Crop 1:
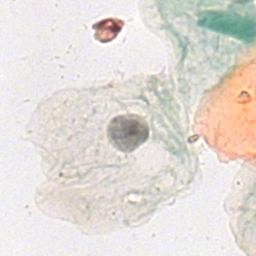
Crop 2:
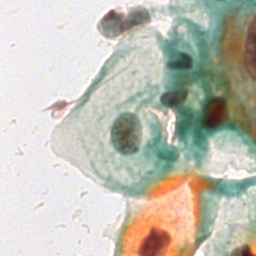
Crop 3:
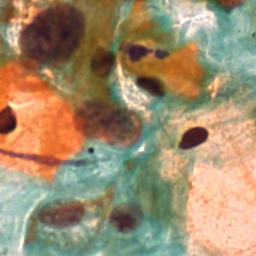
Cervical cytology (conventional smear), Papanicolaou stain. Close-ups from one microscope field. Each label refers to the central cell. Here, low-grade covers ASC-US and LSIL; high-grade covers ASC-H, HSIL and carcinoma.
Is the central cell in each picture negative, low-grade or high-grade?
Crop 1: negative (NILM)
Crop 2: negative (NILM)
Crop 3: negative (NILM)